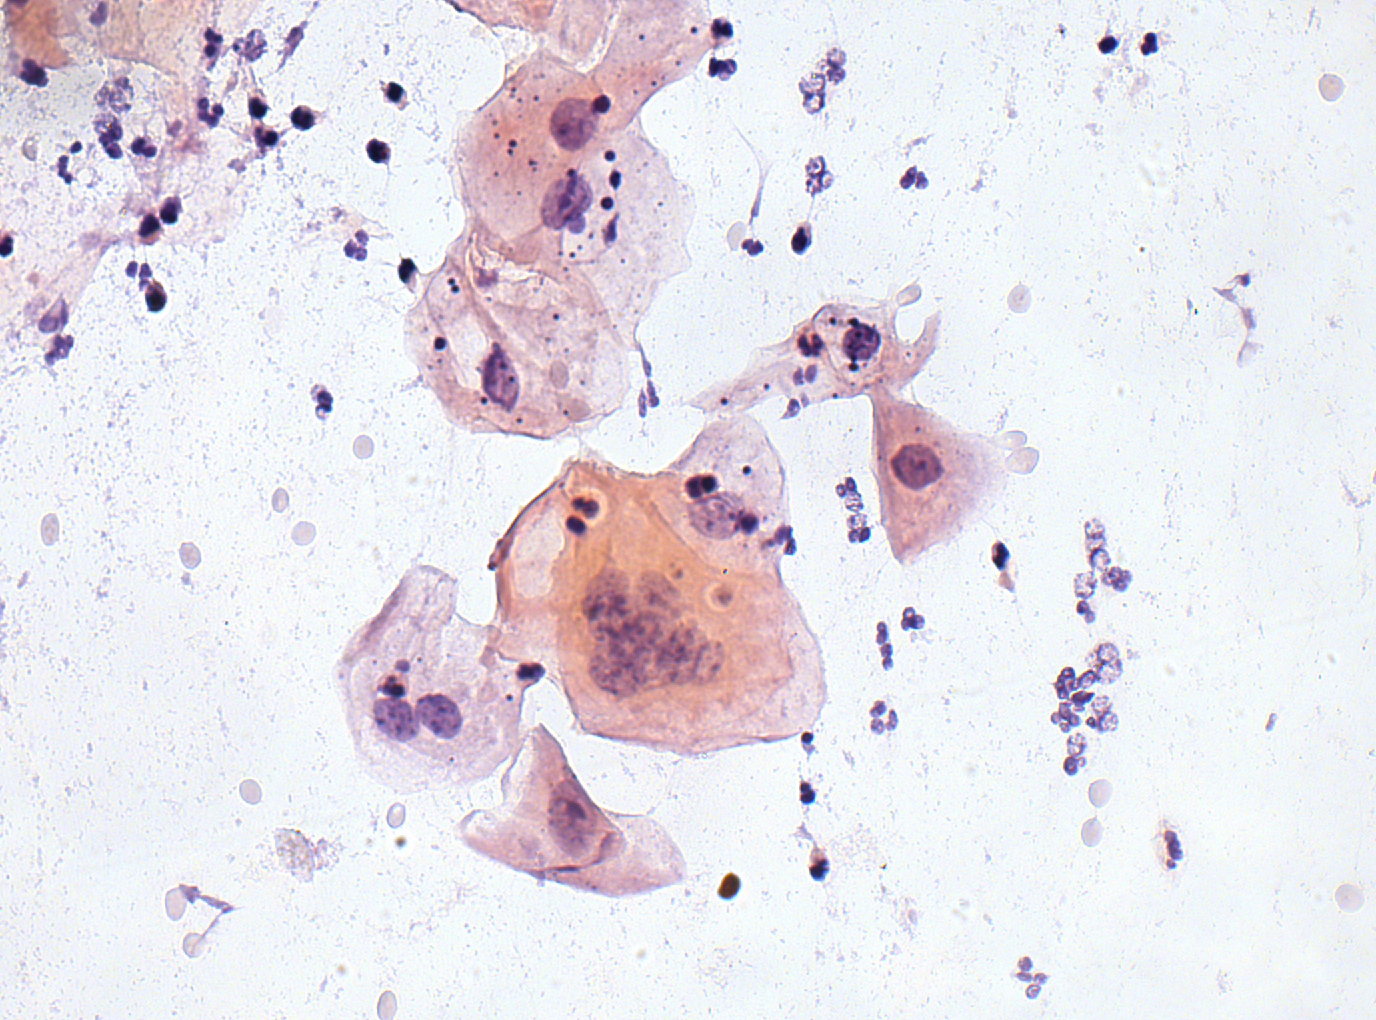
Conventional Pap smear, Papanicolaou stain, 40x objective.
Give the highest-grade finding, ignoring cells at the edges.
Low-grade (ASC-US or LSIL).
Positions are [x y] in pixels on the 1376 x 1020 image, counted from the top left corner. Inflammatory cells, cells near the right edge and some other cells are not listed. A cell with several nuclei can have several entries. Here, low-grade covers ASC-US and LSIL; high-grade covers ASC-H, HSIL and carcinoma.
Low-grade (ASC-US or LSIL): [575 122]; [564 203]; [860 340]; [500 382]; [919 466]; [718 517]; [608 586]; [662 599]; [614 614]; [687 656]; [710 660]; [615 666]; [444 716]; [394 720]; [572 819]